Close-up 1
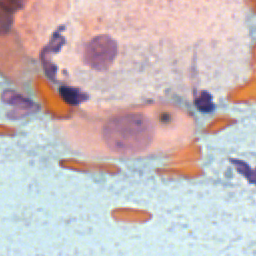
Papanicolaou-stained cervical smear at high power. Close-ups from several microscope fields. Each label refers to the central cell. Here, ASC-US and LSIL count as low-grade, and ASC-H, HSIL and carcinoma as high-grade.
Interpretation: negative (NILM).
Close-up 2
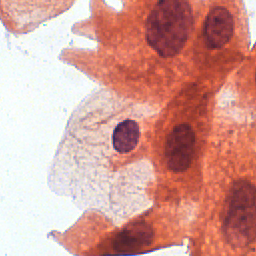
Negative (NILM).